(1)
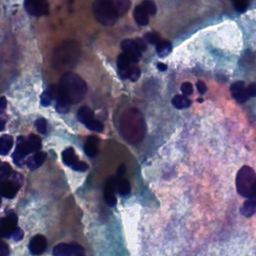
Cervical cytology (conventional smear), Papanicolaou stain.
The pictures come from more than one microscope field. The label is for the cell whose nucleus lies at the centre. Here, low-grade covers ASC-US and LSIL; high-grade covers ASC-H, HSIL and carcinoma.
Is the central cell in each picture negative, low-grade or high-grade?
Read as negative for intraepithelial lesion or malignancy (NILM).
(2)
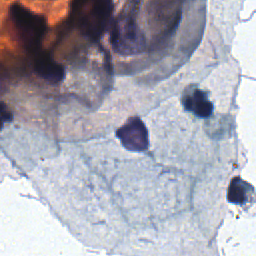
Negative for intraepithelial lesion or malignancy (NILM).
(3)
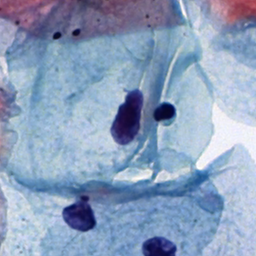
Negative for intraepithelial lesion or malignancy (NILM).
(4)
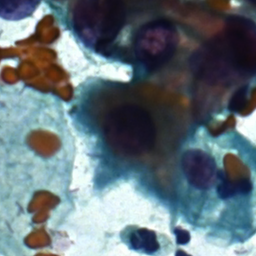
Classified as high-grade.
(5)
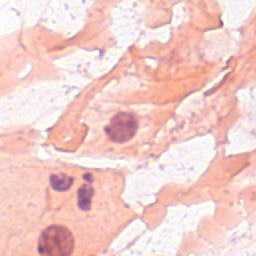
Read as negative for intraepithelial lesion or malignancy (NILM).